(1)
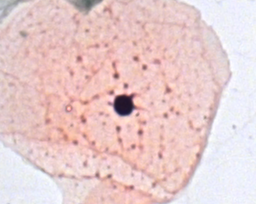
Conventional Pap smear, Papanicolaou stain, 40x objective.
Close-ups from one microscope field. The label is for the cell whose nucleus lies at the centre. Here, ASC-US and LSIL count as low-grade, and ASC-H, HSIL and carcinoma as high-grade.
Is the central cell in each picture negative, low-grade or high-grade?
Seen here: negative (NILM).
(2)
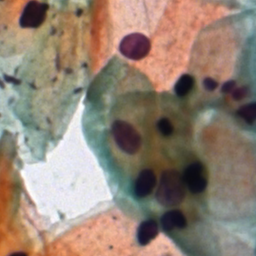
Classified as negative (NILM).
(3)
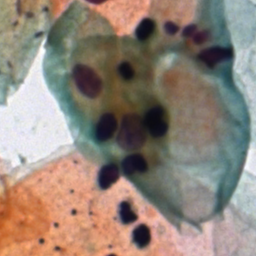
Read as negative (NILM).